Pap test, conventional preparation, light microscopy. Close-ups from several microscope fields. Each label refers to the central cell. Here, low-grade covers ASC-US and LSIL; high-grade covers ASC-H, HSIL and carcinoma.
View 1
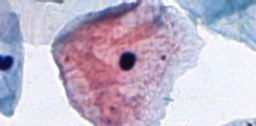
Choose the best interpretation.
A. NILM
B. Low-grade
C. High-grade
A. NILM
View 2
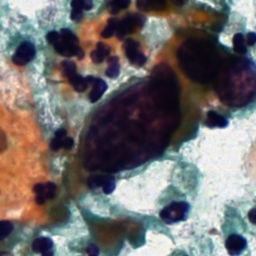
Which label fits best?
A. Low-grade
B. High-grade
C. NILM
B. High-grade
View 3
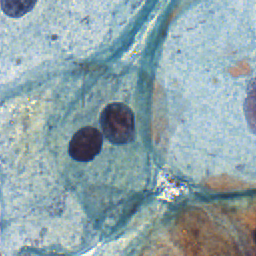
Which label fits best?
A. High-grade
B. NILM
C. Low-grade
B. NILM